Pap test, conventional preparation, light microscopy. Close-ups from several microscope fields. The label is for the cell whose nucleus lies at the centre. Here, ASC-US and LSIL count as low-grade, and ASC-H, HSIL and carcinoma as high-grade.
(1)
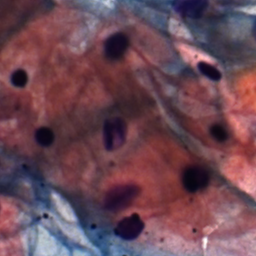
Negative for intraepithelial lesion or malignancy (NILM).
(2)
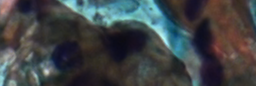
Negative for intraepithelial lesion or malignancy (NILM).
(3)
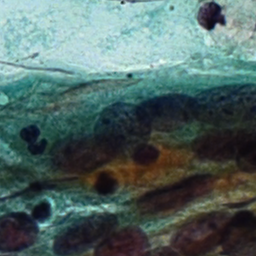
Seen here: high-grade squamous abnormality (ASC-H, HSIL or carcinoma).
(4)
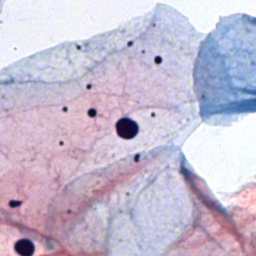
Seen here: negative for intraepithelial lesion or malignancy (NILM).
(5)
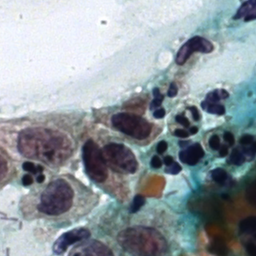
High-grade squamous abnormality (ASC-H, HSIL or carcinoma).